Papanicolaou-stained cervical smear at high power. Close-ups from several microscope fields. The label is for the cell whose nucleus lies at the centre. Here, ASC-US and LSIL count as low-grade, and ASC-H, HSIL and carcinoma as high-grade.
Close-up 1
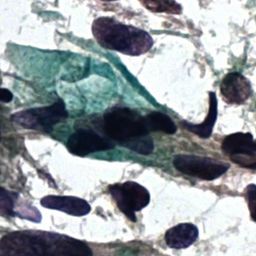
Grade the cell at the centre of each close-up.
Read as negative (NILM).
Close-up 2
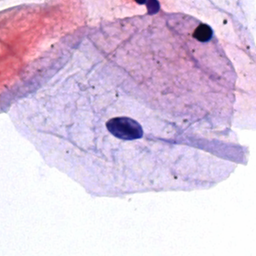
Interpretation: negative (NILM).